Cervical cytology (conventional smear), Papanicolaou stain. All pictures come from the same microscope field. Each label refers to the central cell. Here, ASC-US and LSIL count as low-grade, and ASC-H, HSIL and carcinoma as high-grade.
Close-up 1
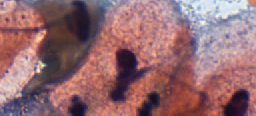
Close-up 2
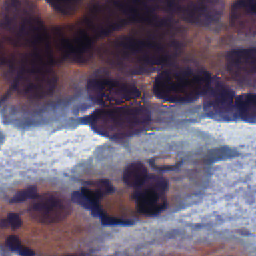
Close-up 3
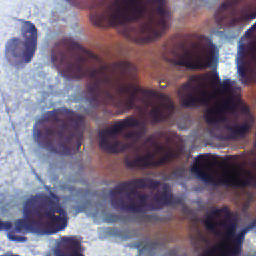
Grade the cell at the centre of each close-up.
Close-up 1: NILM
Close-up 2: high-grade (ASC-H or worse)
Close-up 3: high-grade (ASC-H or worse)